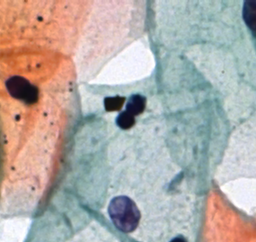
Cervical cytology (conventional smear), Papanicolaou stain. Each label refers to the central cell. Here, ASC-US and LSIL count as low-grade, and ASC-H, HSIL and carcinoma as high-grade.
Grade: NILM